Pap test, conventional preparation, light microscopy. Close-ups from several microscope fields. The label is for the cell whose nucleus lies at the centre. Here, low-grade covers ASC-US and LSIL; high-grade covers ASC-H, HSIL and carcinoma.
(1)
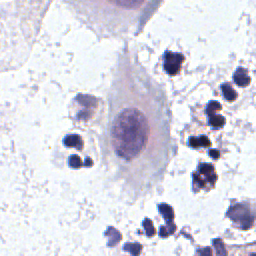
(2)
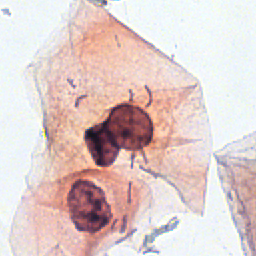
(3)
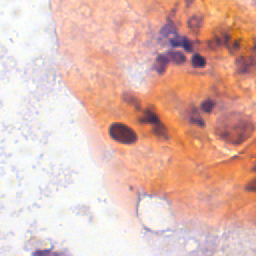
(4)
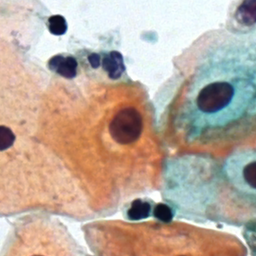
Image 1: negative (NILM)
Image 2: atypical or low-grade squamous change (ASC-US or LSIL)
Image 3: negative (NILM)
Image 4: negative (NILM)